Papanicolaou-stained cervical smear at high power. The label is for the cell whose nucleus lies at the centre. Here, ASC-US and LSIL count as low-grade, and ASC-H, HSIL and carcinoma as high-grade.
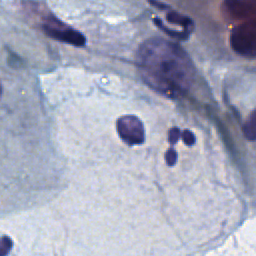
Negative (NILM).